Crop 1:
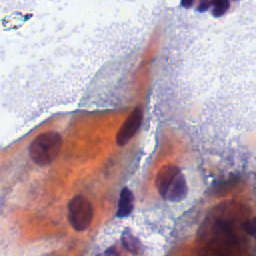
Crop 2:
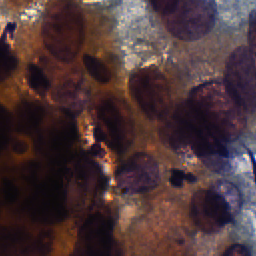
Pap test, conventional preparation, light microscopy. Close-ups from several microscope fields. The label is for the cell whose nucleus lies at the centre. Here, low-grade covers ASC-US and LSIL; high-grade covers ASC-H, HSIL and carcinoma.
Crop 1: negative for intraepithelial lesion or malignancy (NILM)
Crop 2: high-grade